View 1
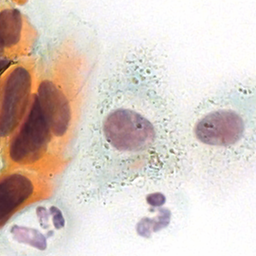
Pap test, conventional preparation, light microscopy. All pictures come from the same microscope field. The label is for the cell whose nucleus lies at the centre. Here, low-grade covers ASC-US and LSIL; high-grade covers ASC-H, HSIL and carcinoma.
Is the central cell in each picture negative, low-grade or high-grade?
Seen here: high-grade range, ASC-H to squamous cell carcinoma.
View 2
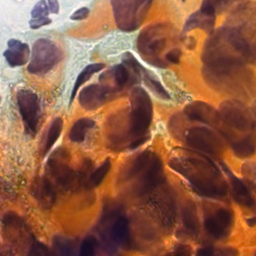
Interpretation: high-grade range, ASC-H to squamous cell carcinoma.
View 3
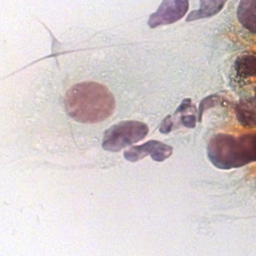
Interpretation: high-grade range, ASC-H to squamous cell carcinoma.
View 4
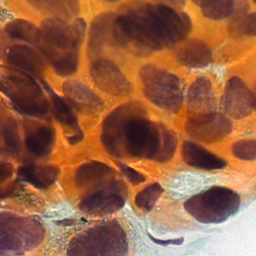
Classified as high-grade range, ASC-H to squamous cell carcinoma.
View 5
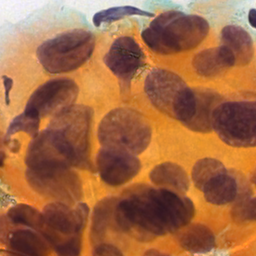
Seen here: high-grade range, ASC-H to squamous cell carcinoma.
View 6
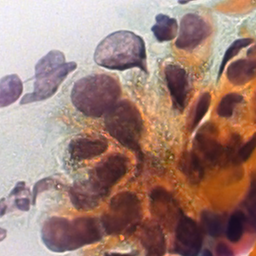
Interpretation: high-grade range, ASC-H to squamous cell carcinoma.